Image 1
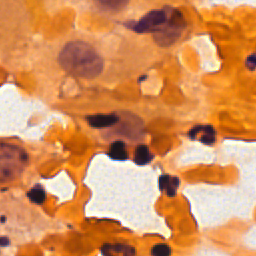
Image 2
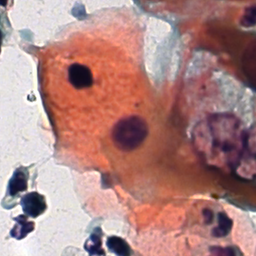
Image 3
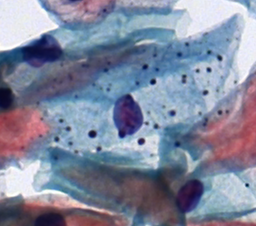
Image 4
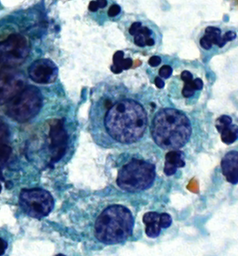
Conventional Pap smear, Papanicolaou stain, 40x objective.
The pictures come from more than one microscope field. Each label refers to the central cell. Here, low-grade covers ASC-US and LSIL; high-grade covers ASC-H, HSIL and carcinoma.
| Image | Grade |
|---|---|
| 1 | negative for intraepithelial lesion or malignancy (NILM) |
| 2 | negative for intraepithelial lesion or malignancy (NILM) |
| 3 | negative for intraepithelial lesion or malignancy (NILM) |
| 4 | high-grade squamous abnormality (ASC-H, HSIL or carcinoma) |